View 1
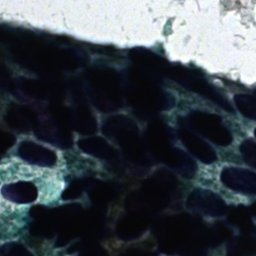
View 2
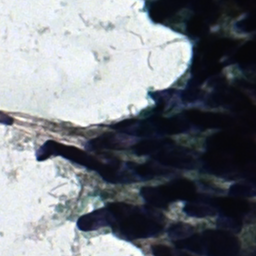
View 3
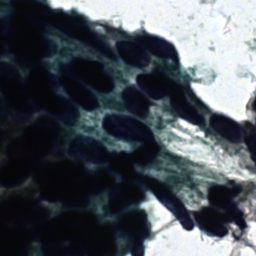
Conventional Pap smear, Papanicolaou stain, 40x objective.
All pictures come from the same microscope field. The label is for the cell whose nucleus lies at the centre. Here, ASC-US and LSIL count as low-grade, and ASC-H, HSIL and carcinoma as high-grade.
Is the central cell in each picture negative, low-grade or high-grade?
View 1: high-grade (ASC-H or worse)
View 2: high-grade (ASC-H or worse)
View 3: high-grade (ASC-H or worse)